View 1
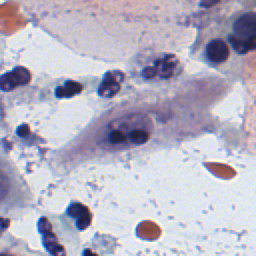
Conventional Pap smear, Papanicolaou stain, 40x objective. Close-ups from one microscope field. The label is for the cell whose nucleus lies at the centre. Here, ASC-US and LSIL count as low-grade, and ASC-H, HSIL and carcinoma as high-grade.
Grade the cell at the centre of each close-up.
Seen here: NILM.
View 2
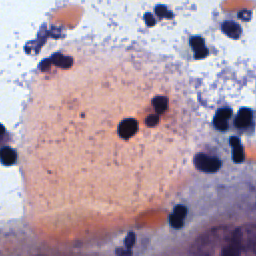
Seen here: NILM.
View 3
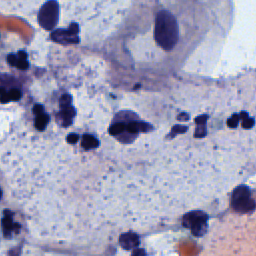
NILM.
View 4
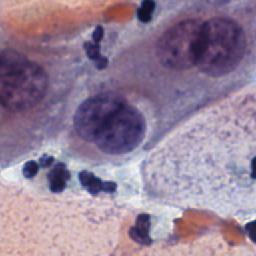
Read as low-grade.
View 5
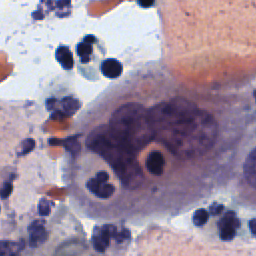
Interpretation: low-grade.
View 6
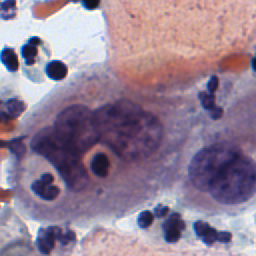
Classified as low-grade.